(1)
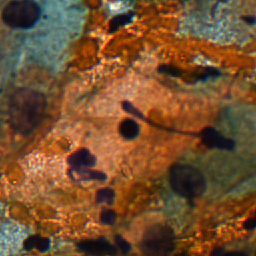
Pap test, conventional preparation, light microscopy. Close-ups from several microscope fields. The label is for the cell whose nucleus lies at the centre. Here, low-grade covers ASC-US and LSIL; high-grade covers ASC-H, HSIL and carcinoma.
NILM.
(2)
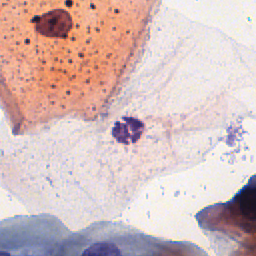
Classified as NILM.
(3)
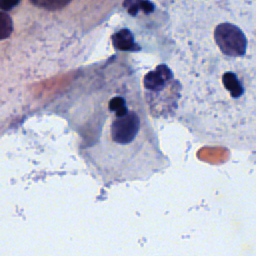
Classified as NILM.
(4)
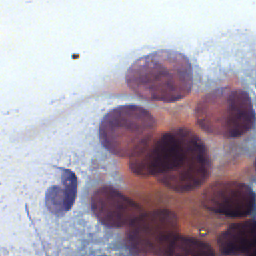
Interpretation: high-grade (ASC-H or worse).
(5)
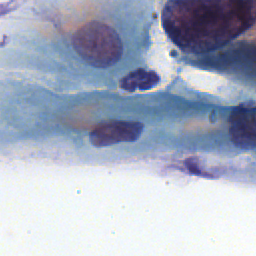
NILM.